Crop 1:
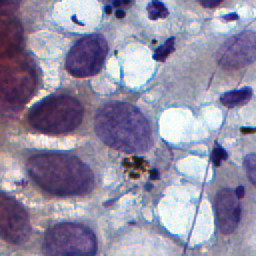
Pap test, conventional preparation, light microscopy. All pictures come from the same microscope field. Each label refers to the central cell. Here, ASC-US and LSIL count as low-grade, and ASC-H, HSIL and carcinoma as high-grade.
Classified as high-grade squamous abnormality (ASC-H, HSIL or carcinoma).
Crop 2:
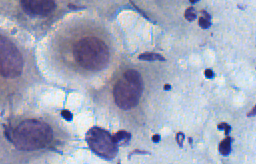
Negative for intraepithelial lesion or malignancy (NILM).
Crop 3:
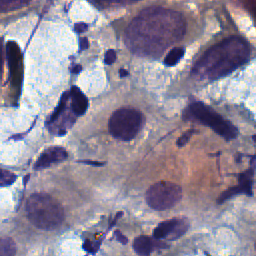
Classified as negative for intraepithelial lesion or malignancy (NILM).
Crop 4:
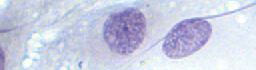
Negative for intraepithelial lesion or malignancy (NILM).
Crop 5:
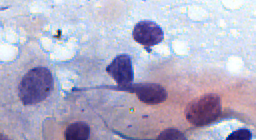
Seen here: negative for intraepithelial lesion or malignancy (NILM).
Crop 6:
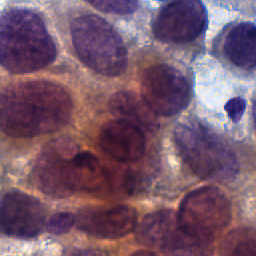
Classified as high-grade squamous abnormality (ASC-H, HSIL or carcinoma).
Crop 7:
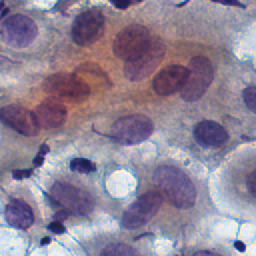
Seen here: negative for intraepithelial lesion or malignancy (NILM).
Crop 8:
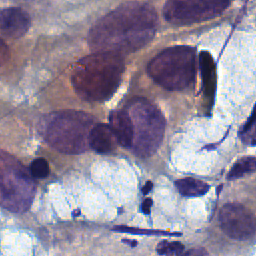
Classified as high-grade squamous abnormality (ASC-H, HSIL or carcinoma).